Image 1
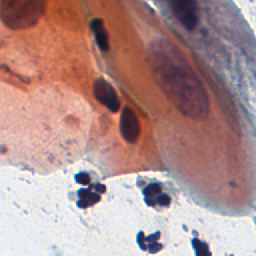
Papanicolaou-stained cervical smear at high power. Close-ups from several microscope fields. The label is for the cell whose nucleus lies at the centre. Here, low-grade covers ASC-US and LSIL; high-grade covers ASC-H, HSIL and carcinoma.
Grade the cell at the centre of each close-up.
Classified as negative for intraepithelial lesion or malignancy (NILM).
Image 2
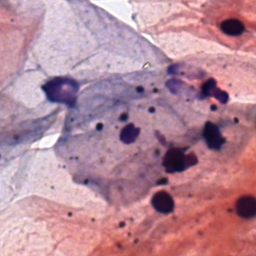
Classified as negative for intraepithelial lesion or malignancy (NILM).
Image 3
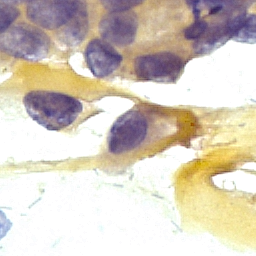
Classified as low-grade.
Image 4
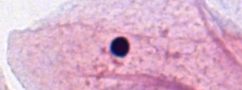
Interpretation: negative for intraepithelial lesion or malignancy (NILM).
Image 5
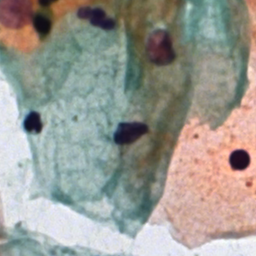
Negative for intraepithelial lesion or malignancy (NILM).
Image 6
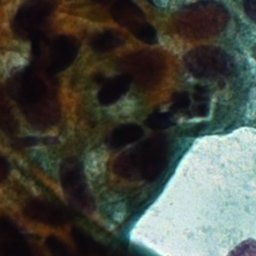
Read as high-grade (ASC-H or worse).
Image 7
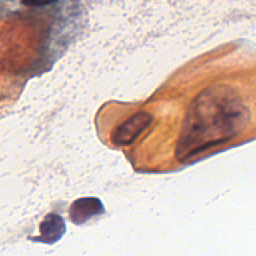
Low-grade.
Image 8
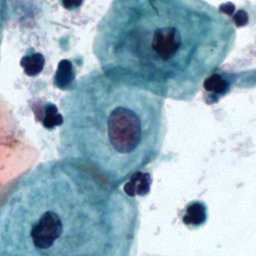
Negative for intraepithelial lesion or malignancy (NILM).